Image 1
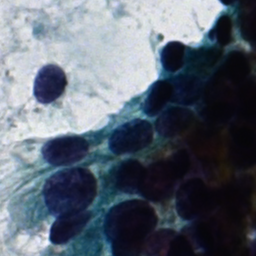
Cervical cytology (conventional smear), Papanicolaou stain.
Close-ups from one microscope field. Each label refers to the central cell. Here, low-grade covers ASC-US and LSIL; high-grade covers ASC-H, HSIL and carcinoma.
Grade: high-grade (ASC-H or worse)
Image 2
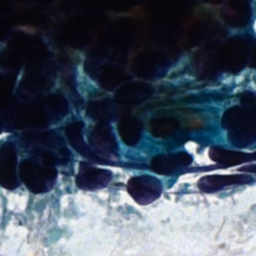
Grade: high-grade (ASC-H or worse)
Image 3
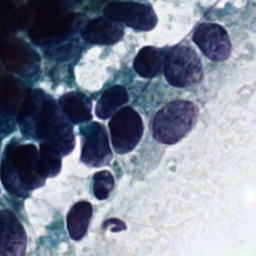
Grade: high-grade (ASC-H or worse)
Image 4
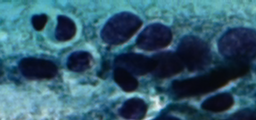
Grade: high-grade (ASC-H or worse)
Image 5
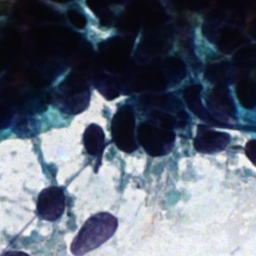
Grade: high-grade (ASC-H or worse)